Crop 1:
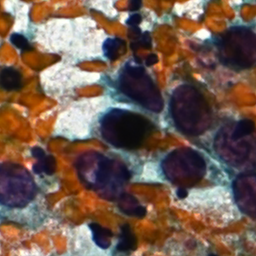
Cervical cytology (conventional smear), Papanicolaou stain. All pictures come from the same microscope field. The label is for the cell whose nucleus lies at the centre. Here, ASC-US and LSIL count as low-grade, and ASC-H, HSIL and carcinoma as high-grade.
Seen here: high-grade squamous abnormality (ASC-H, HSIL or carcinoma).
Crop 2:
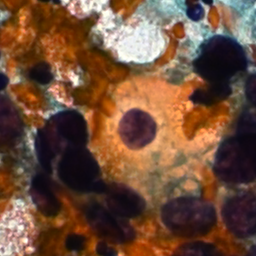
Classified as negative for intraepithelial lesion or malignancy (NILM).
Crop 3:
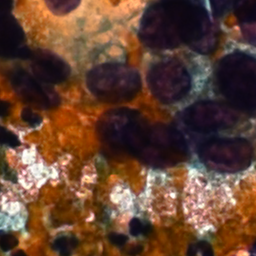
Seen here: high-grade squamous abnormality (ASC-H, HSIL or carcinoma).
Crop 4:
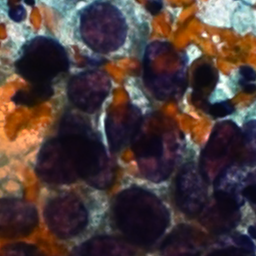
High-grade squamous abnormality (ASC-H, HSIL or carcinoma).
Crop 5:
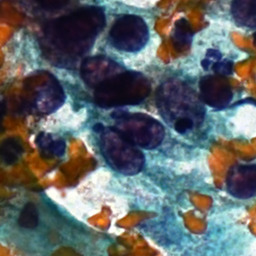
Interpretation: high-grade squamous abnormality (ASC-H, HSIL or carcinoma).
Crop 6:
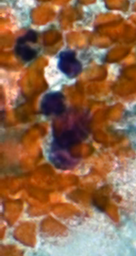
Interpretation: high-grade squamous abnormality (ASC-H, HSIL or carcinoma).